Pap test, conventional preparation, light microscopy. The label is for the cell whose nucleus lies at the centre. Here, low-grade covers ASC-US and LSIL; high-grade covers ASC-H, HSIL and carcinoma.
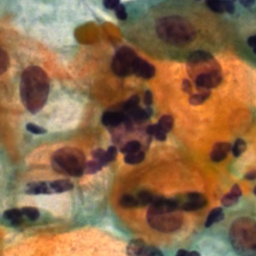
Negative for intraepithelial lesion or malignancy (NILM).